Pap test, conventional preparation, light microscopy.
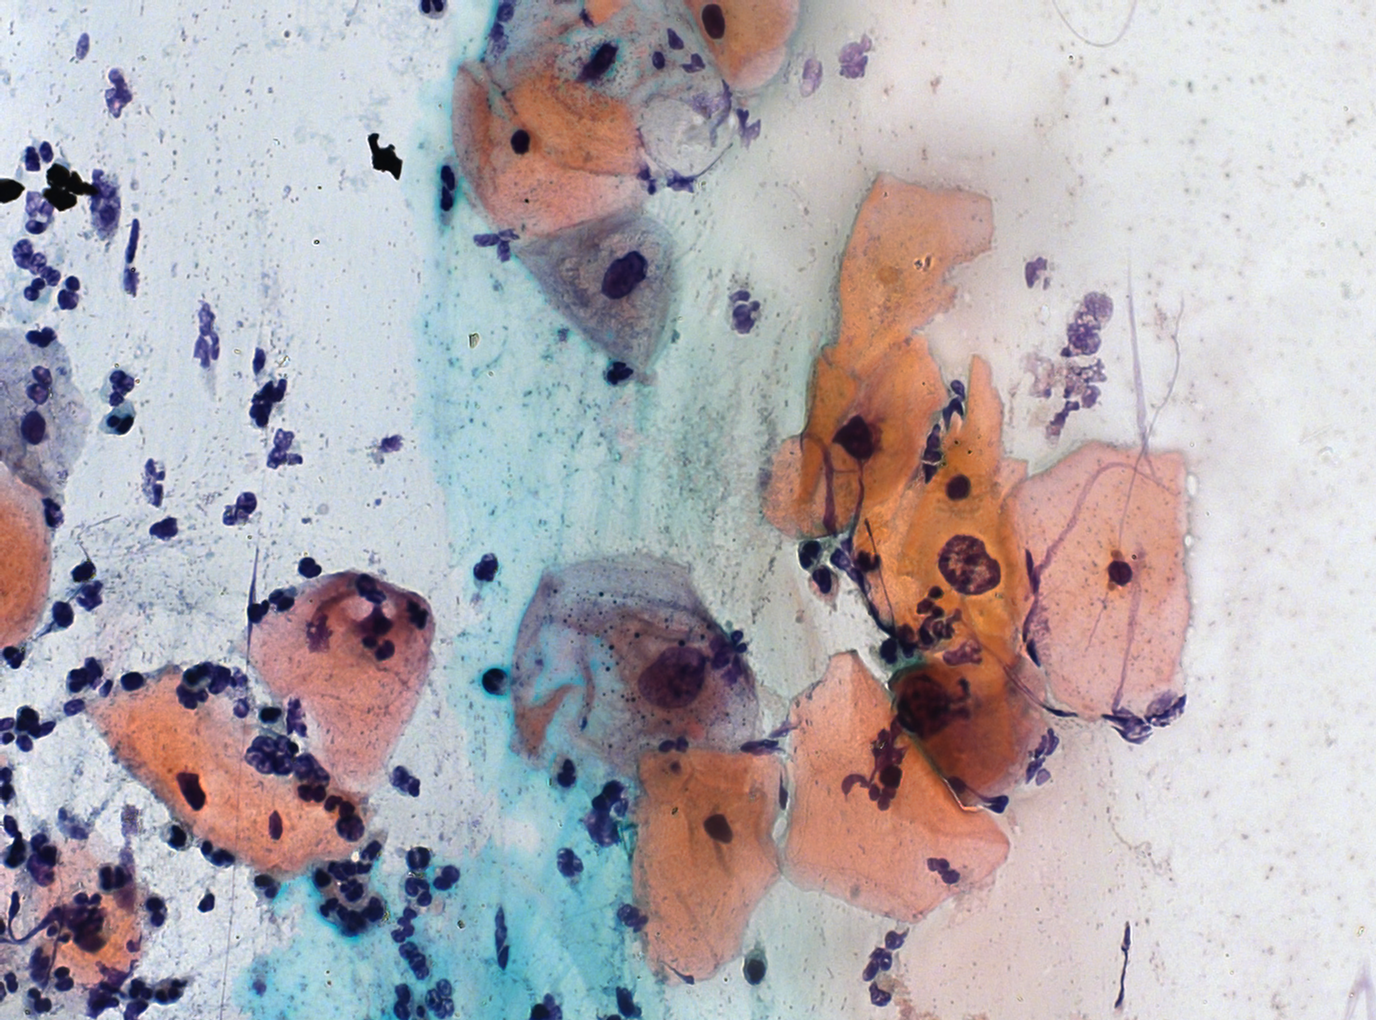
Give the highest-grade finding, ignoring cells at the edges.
Low-grade (ASC-US or LSIL).
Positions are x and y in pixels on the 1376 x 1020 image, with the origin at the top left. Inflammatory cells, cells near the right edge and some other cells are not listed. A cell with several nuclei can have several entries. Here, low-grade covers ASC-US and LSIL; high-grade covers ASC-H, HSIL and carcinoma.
Atypical or low-grade squamous change (ASC-US or LSIL): x=620, y=272; x=857, y=433; x=968, y=563; x=673, y=680; x=924, y=702
Negative (NILM): x=717, y=16; x=608, y=58; x=520, y=138; x=28, y=422; x=958, y=487; x=1122, y=571; x=379, y=626; x=892, y=778; x=194, y=792; x=275, y=822; x=720, y=826
Listed nuclei by grade: 11 NILM and 5 low-grade.